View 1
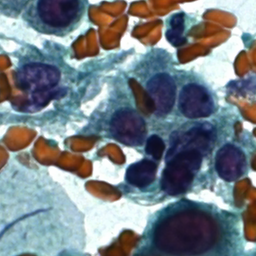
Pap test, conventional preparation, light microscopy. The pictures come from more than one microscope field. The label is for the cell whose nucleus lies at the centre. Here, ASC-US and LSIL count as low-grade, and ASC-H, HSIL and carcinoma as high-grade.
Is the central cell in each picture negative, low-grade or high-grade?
Seen here: NILM.
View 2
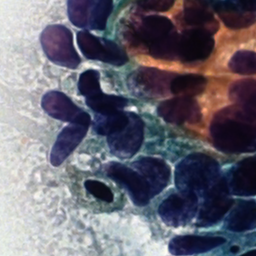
Classified as high-grade.
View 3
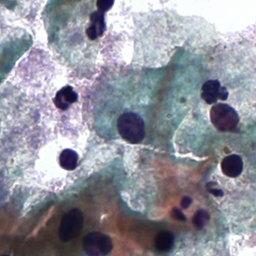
Seen here: NILM.
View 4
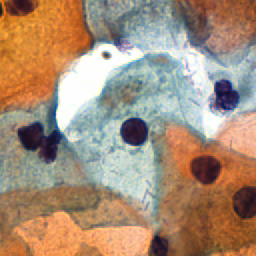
Read as NILM.
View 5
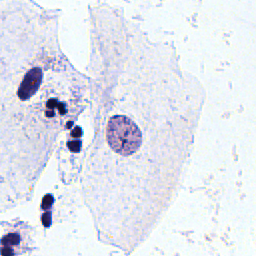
NILM.